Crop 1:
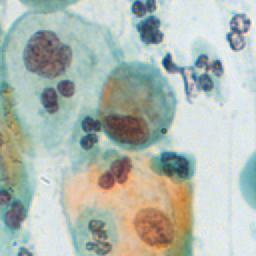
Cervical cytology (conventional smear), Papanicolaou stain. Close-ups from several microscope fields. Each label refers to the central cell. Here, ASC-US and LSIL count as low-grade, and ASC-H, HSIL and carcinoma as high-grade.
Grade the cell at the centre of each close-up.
NILM.
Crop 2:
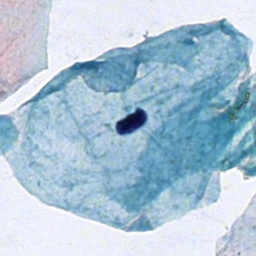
Read as NILM.
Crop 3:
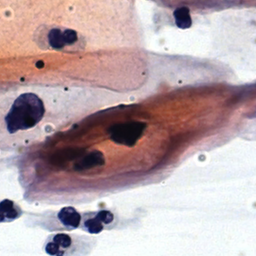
Classified as low-grade (ASC-US or LSIL).
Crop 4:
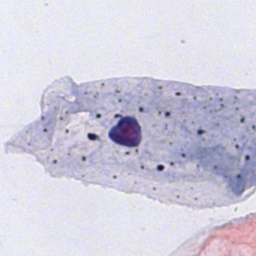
Seen here: NILM.
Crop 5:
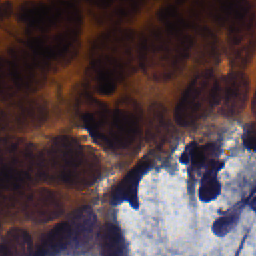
Interpretation: high-grade squamous abnormality (ASC-H, HSIL or carcinoma).
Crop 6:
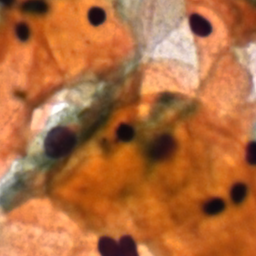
Seen here: NILM.
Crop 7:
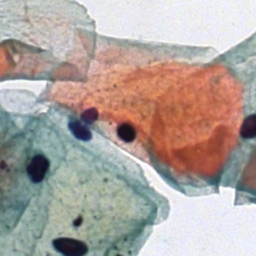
Classified as NILM.
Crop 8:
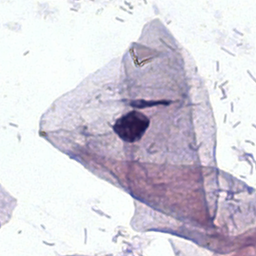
NILM.